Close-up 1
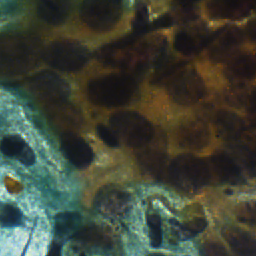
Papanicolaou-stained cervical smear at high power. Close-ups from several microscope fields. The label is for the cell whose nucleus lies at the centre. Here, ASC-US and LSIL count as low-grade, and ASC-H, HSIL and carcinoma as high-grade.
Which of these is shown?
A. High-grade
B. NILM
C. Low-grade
A. High-grade
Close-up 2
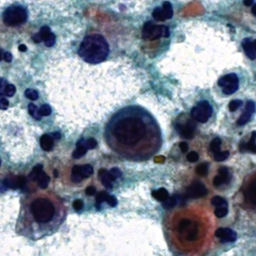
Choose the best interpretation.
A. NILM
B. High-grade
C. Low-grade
B. High-grade
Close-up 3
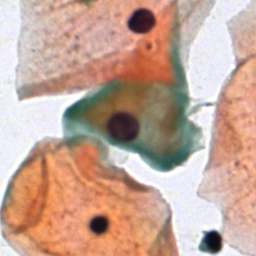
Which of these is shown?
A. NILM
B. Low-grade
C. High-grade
A. NILM